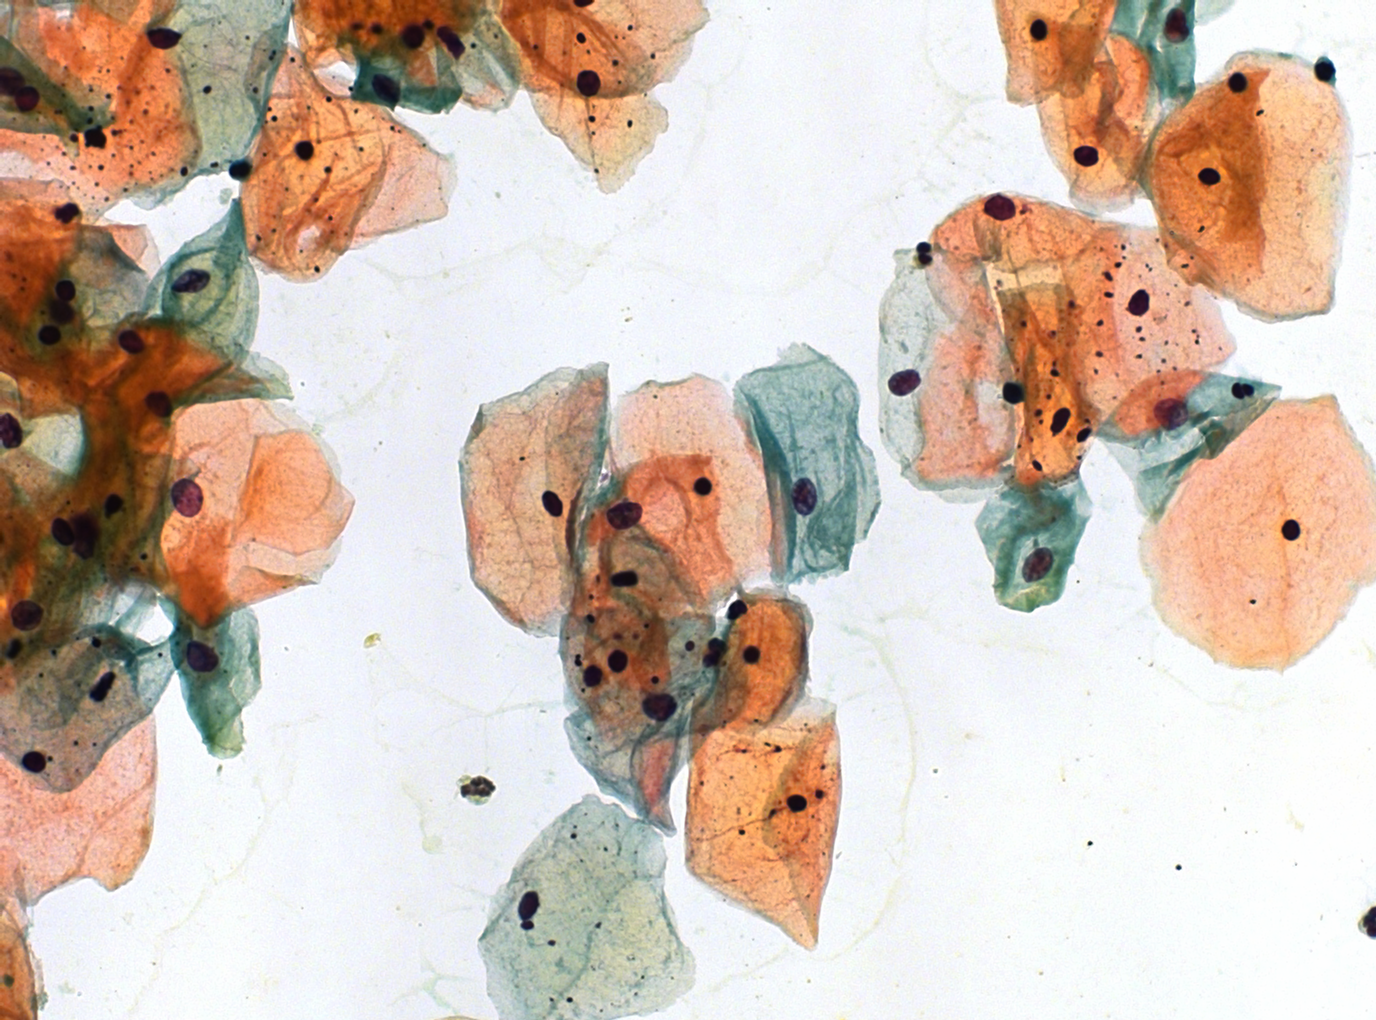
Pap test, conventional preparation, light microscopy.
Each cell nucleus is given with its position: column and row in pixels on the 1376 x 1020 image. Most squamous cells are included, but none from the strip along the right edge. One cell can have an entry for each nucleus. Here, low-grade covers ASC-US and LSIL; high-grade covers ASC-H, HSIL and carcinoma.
NILM at column 1180, row 22
NILM at column 1041, row 27
NILM at column 414, row 31
NILM at column 164, row 36
NILM at column 10, row 76
NILM at column 1240, row 82
NILM at column 590, row 83
NILM at column 387, row 86
NILM at column 23, row 98
NILM at column 94, row 137
NILM at column 308, row 147
NILM at column 1086, row 156
NILM at column 1212, row 177
NILM at column 1000, row 206
NILM at column 192, row 279
NILM at column 66, row 284
NILM at column 1140, row 299
NILM at column 50, row 335
NILM at column 133, row 339
NILM at column 905, row 382
NILM at column 160, row 396
NILM at column 1173, row 411
NILM at column 1064, row 418
NILM at column 702, row 483
NILM at column 806, row 493
NILM at column 190, row 494
NILM at column 553, row 501
NILM at column 625, row 514
NILM at column 60, row 529
NILM at column 85, row 545
NILM at column 1042, row 557
NILM at column 627, row 576
NILM at column 30, row 616
NILM at column 204, row 656
NILM at column 752, row 656
NILM at column 622, row 659
NILM at column 103, row 687
NILM at column 668, row 702
NILM at column 32, row 760
NILM at column 799, row 797
NILM at column 531, row 905
Listed nuclei by grade: 41 NILM.
Most severe finding listed: negative (NILM).